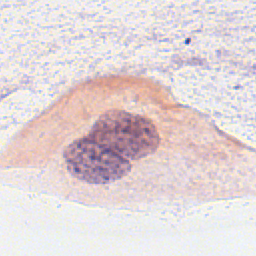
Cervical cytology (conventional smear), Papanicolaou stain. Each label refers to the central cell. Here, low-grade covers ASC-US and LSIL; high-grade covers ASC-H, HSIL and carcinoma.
Interpretation: low-grade range, ASC-US to LSIL.